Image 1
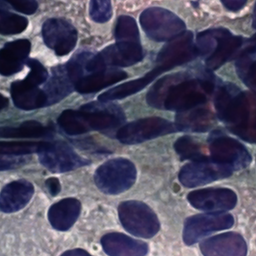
Conventional Pap smear, Papanicolaou stain, 40x objective.
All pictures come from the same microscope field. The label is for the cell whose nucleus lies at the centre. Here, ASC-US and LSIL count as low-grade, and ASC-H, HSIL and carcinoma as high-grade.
Grade: high-grade (ASC-H or worse)
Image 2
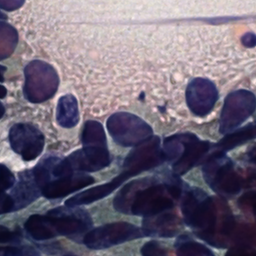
Grade: high-grade (ASC-H or worse)
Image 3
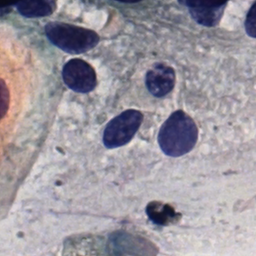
Grade: high-grade (ASC-H or worse)
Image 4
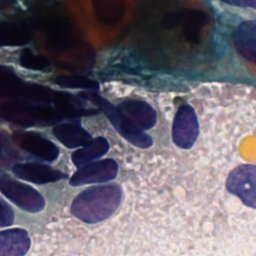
Grade: high-grade (ASC-H or worse)
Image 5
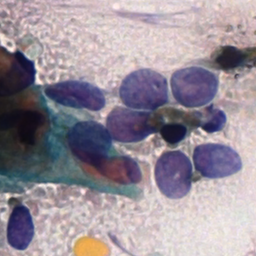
Grade: high-grade (ASC-H or worse)
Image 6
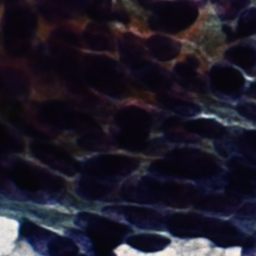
Grade: high-grade (ASC-H or worse)
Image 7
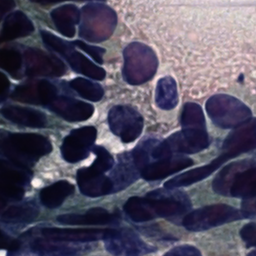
Grade: high-grade (ASC-H or worse)
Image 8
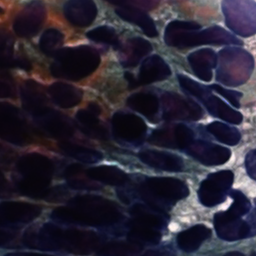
Grade: high-grade (ASC-H or worse)